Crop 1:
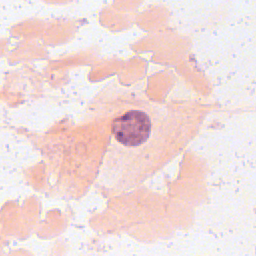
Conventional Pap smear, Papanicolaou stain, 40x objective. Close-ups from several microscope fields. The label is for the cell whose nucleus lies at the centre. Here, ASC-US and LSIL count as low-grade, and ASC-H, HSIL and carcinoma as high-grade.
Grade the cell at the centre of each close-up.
Seen here: negative (NILM).
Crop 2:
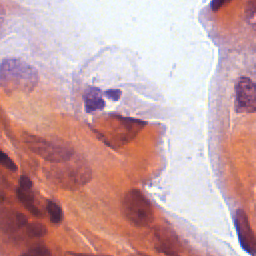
Seen here: atypical or low-grade squamous change (ASC-US or LSIL).
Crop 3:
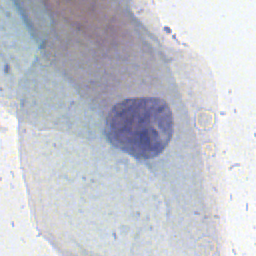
Atypical or low-grade squamous change (ASC-US or LSIL).
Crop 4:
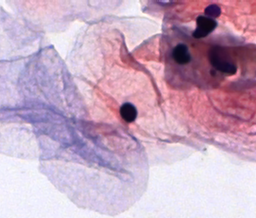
Negative (NILM).
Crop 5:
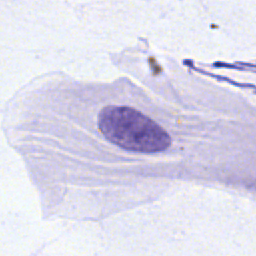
Seen here: atypical or low-grade squamous change (ASC-US or LSIL).
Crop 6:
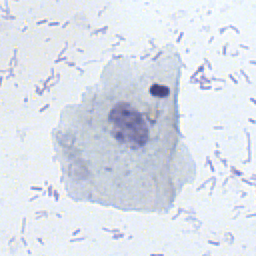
Seen here: negative (NILM).